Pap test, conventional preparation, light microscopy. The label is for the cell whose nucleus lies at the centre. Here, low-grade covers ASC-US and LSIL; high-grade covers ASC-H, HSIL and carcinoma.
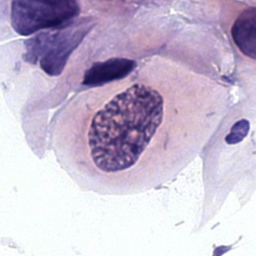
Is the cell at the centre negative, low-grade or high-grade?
Interpretation: low-grade.